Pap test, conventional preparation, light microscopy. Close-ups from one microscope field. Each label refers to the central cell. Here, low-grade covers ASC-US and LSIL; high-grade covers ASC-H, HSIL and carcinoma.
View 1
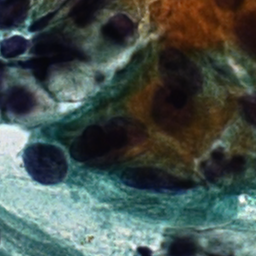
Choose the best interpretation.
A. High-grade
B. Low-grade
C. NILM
A. High-grade
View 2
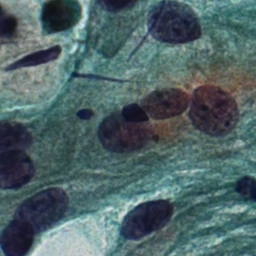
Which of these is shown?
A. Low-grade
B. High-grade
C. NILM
A. Low-grade